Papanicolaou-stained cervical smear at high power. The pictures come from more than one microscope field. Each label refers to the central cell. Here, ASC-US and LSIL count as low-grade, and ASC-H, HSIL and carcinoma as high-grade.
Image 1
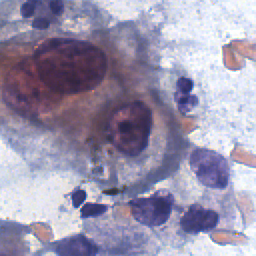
{"grade": "low-grade"}
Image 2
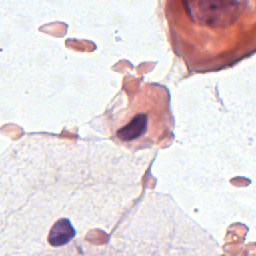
{"grade": "NILM"}